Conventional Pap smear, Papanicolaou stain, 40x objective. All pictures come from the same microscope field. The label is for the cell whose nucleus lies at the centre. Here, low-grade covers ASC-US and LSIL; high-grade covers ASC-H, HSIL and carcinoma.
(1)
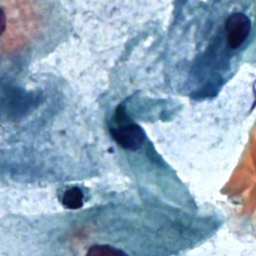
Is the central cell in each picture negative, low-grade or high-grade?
Read as negative (NILM).
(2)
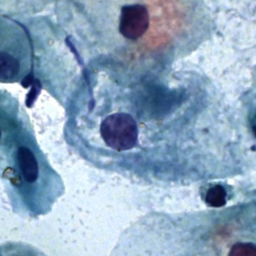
Negative (NILM).
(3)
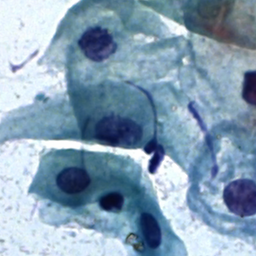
Seen here: negative (NILM).
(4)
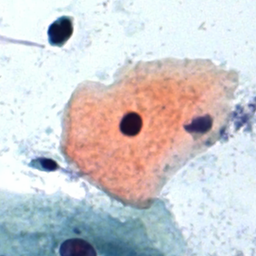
Seen here: negative (NILM).
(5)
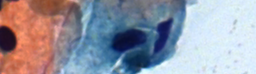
Negative (NILM).